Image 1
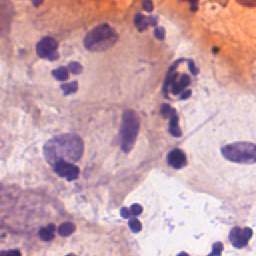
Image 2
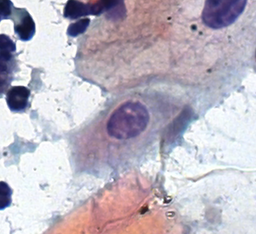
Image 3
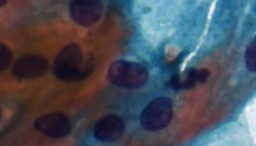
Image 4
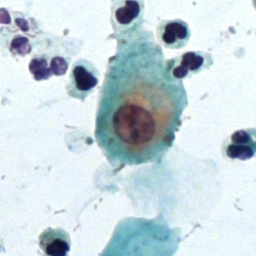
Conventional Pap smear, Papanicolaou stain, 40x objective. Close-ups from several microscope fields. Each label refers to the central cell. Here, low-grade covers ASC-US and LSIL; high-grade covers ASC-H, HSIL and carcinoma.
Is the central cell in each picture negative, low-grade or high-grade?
Image 1: NILM
Image 2: atypical or low-grade squamous change (ASC-US or LSIL)
Image 3: NILM
Image 4: NILM